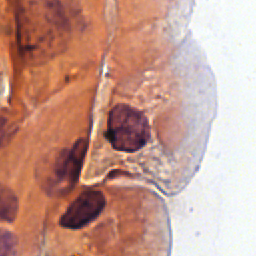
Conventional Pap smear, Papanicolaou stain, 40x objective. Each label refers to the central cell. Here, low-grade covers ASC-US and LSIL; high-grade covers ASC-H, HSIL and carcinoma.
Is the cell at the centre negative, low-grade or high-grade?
Seen here: atypical or low-grade squamous change (ASC-US or LSIL).